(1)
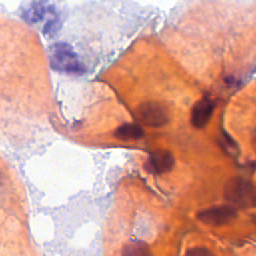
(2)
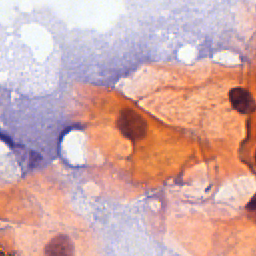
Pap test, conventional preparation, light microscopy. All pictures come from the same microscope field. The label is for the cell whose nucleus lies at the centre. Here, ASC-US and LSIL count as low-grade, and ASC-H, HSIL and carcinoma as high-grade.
Image 1: negative (NILM)
Image 2: negative (NILM)